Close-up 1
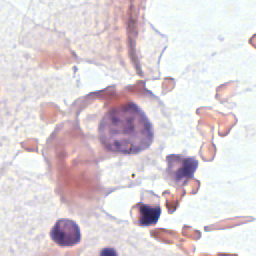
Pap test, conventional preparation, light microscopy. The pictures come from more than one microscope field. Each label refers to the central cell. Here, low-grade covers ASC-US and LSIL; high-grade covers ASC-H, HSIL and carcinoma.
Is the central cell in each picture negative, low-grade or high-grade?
Seen here: low-grade.
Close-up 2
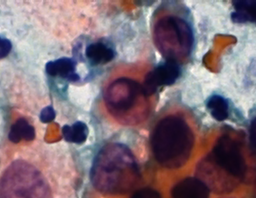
Seen here: high-grade.
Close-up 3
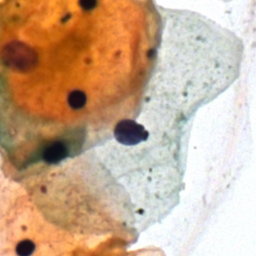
Interpretation: negative for intraepithelial lesion or malignancy (NILM).
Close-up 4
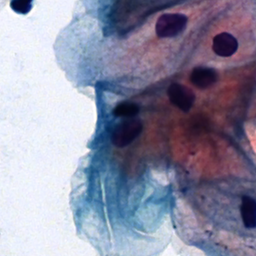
Classified as negative for intraepithelial lesion or malignancy (NILM).